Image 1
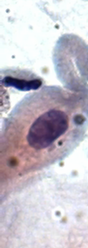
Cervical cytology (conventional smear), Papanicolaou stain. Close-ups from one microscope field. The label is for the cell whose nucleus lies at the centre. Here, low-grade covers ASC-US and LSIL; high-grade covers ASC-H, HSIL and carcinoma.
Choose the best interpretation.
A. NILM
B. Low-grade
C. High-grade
B. Low-grade
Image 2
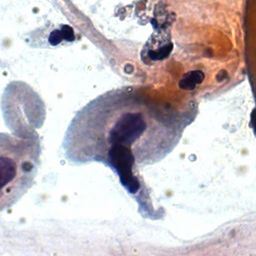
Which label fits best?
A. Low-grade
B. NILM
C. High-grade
A. Low-grade